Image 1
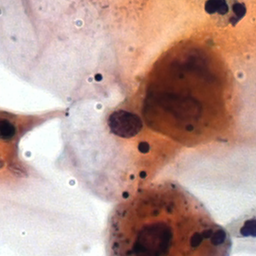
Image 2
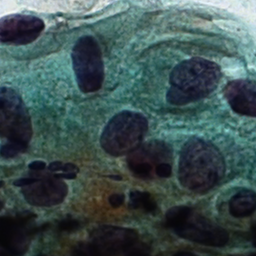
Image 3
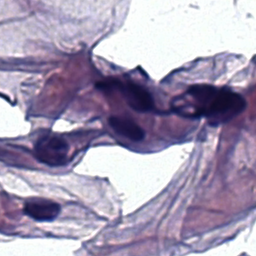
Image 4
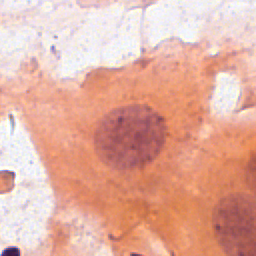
Papanicolaou-stained cervical smear at high power.
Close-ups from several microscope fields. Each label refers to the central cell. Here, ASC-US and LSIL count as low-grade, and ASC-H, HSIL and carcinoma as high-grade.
Image 1: negative for intraepithelial lesion or malignancy (NILM)
Image 2: high-grade (ASC-H or worse)
Image 3: negative for intraepithelial lesion or malignancy (NILM)
Image 4: low-grade (ASC-US or LSIL)